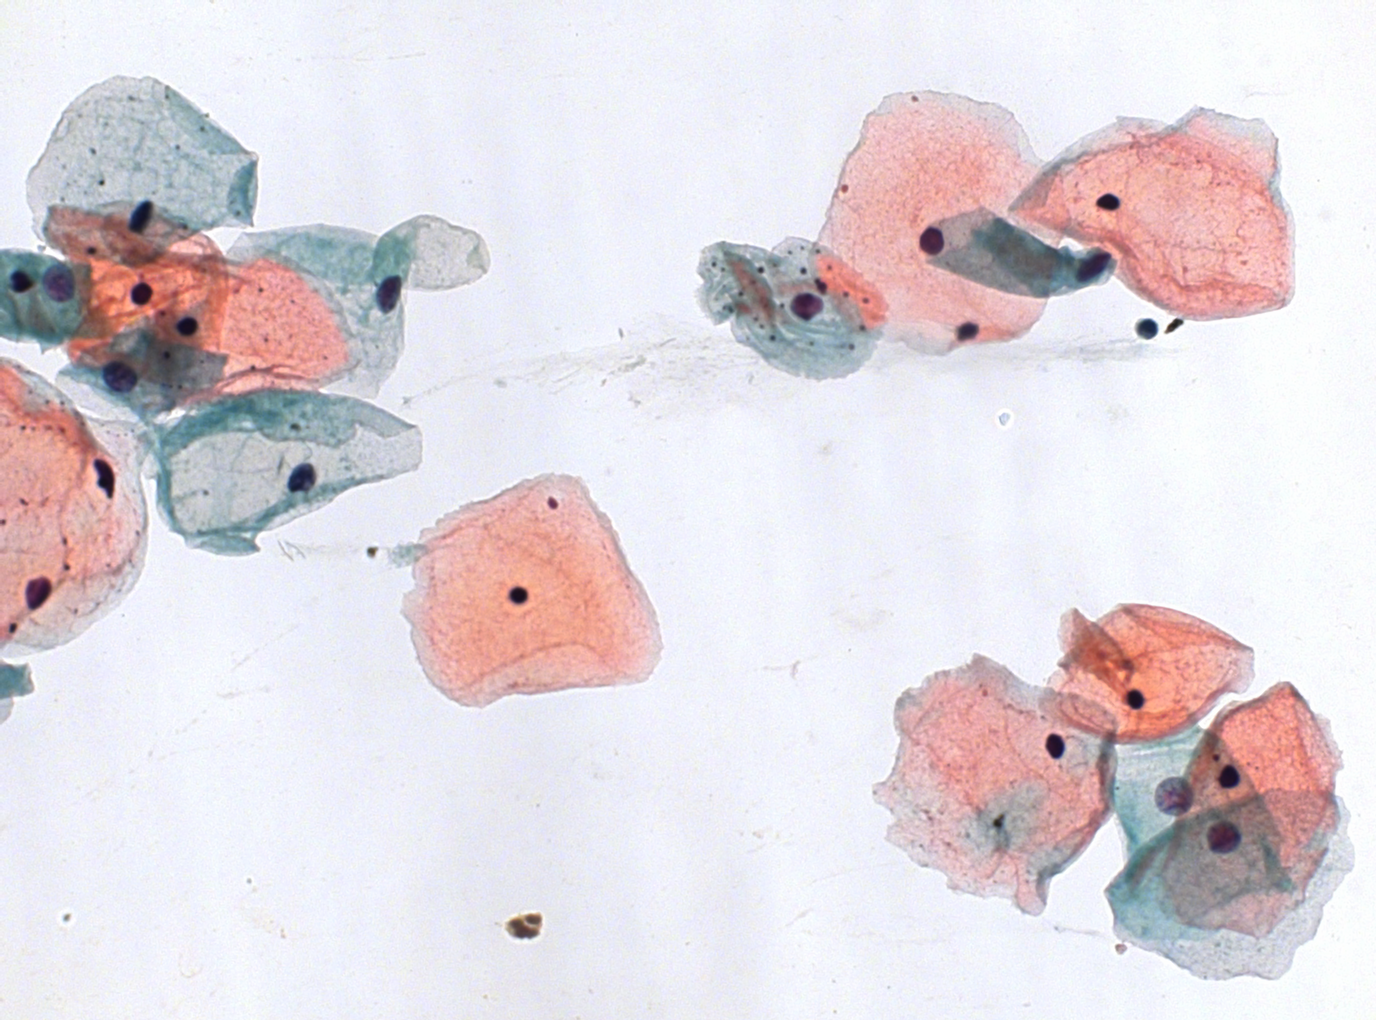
Conventional Pap smear, Papanicolaou stain, 40x objective.
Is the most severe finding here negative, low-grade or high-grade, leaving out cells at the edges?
NILM.
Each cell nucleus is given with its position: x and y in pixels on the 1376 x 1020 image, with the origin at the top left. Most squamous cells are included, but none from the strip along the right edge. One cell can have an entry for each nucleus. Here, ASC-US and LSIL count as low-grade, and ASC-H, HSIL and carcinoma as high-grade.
- x=1108, y=200: NILM
- x=140, y=220: NILM
- x=930, y=239: NILM
- x=69, y=282: NILM
- x=397, y=290: NILM
- x=143, y=295: NILM
- x=818, y=303: NILM
- x=189, y=323: NILM
- x=119, y=373: NILM
- x=297, y=473: NILM
- x=108, y=476: NILM
- x=36, y=589: NILM
- x=522, y=592: NILM
- x=1134, y=701: NILM
- x=1055, y=741: NILM
- x=1229, y=779: NILM
- x=1177, y=806: NILM
- x=1220, y=827: NILM